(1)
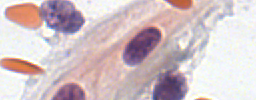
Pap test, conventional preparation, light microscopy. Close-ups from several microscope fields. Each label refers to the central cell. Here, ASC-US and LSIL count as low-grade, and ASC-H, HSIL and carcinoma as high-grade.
Read as negative (NILM).
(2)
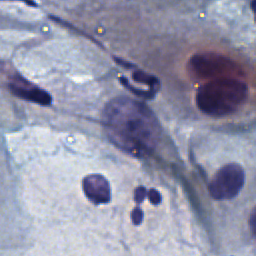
Interpretation: low-grade.
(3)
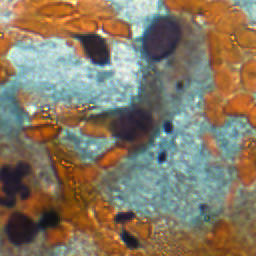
Seen here: negative (NILM).
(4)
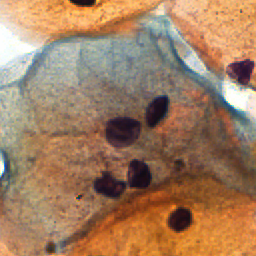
Classified as negative (NILM).
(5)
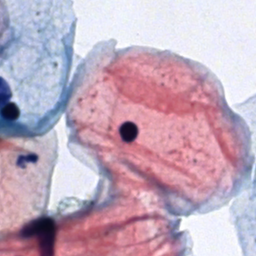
Negative (NILM).